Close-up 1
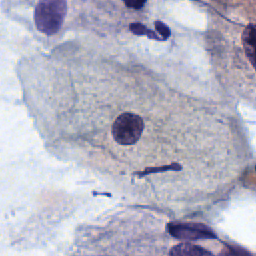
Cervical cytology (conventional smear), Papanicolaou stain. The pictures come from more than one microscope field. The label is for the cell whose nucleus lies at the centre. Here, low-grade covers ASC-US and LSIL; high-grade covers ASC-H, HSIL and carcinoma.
Classified as negative for intraepithelial lesion or malignancy (NILM).
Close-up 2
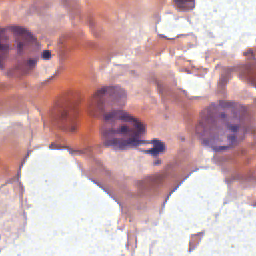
Classified as atypical or low-grade squamous change (ASC-US or LSIL).
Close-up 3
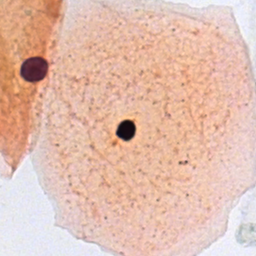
Classified as negative for intraepithelial lesion or malignancy (NILM).